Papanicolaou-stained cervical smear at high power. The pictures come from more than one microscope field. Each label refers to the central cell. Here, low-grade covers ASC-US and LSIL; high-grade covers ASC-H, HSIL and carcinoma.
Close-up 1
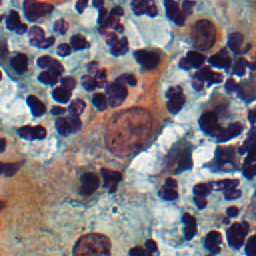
Interpretation: NILM.
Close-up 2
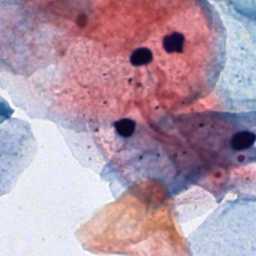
Seen here: NILM.
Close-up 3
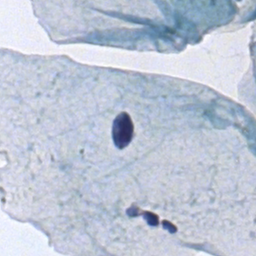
Interpretation: NILM.